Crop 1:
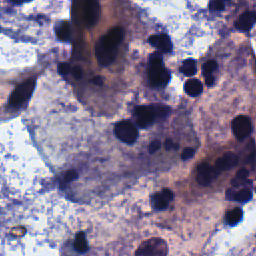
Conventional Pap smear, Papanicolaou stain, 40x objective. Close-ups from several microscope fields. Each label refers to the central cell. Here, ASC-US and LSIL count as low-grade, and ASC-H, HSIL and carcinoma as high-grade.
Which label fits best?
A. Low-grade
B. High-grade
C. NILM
C. NILM
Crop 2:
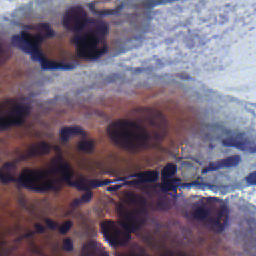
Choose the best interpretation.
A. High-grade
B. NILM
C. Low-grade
B. NILM
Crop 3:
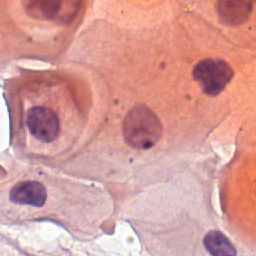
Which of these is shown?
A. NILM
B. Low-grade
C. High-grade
A. NILM